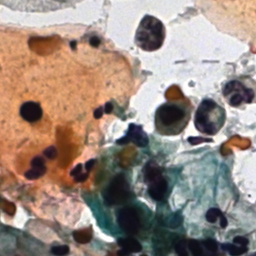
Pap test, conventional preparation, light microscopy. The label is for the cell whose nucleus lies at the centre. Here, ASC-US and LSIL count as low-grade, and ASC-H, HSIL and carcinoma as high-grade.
Read as negative (NILM).